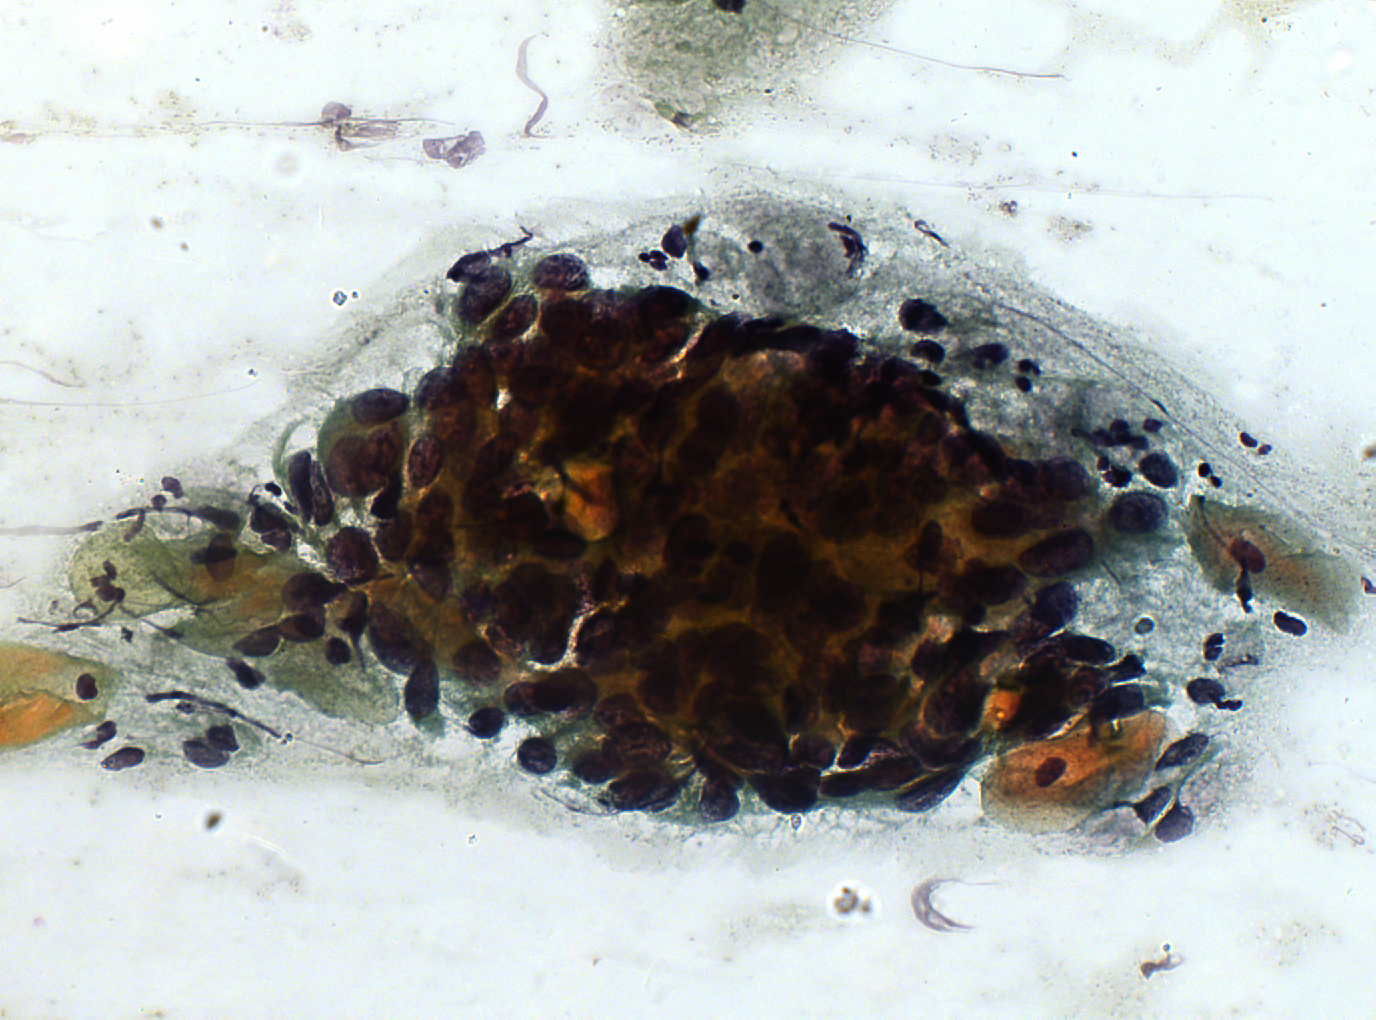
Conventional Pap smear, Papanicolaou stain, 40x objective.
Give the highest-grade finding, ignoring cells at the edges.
High-grade (ASC-H or worse).
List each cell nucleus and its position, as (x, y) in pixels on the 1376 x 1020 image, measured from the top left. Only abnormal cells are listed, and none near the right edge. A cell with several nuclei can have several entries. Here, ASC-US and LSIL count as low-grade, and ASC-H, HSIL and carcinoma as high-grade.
1. High-grade: (554, 267)
2. High-grade: (482, 290)
3. High-grade: (673, 303)
4. High-grade: (527, 311)
5. High-grade: (765, 328)
6. High-grade: (798, 335)
7. High-grade: (668, 342)
8. High-grade: (613, 343)
9. High-grade: (475, 377)
10. High-grade: (448, 381)
11. High-grade: (539, 381)
12. High-grade: (578, 389)
13. High-grade: (380, 404)
14. High-grade: (722, 408)
15. High-grade: (453, 412)
16. High-grade: (659, 413)
17. High-grade: (707, 444)
18. High-grade: (372, 455)
19. High-grade: (644, 458)
20. High-grade: (352, 464)
21. High-grade: (432, 467)
22. High-grade: (302, 480)
23. High-grade: (1079, 492)
24. High-grade: (327, 501)
25. High-grade: (443, 507)
26. High-grade: (893, 510)
27. High-grade: (1139, 511)
28. High-grade: (1005, 515)
29. High-grade: (263, 520)
30. High-grade: (390, 534)
31. High-grade: (694, 535)
32. High-grade: (443, 537)
33. High-grade: (1063, 554)
34. High-grade: (359, 556)
35. High-grade: (779, 561)
36. High-grade: (732, 569)
37. High-grade: (429, 570)
38. High-grade: (1005, 572)
39. High-grade: (529, 595)
40. High-grade: (470, 597)
41. High-grade: (829, 599)
42. High-grade: (1053, 607)
43. High-grade: (1035, 612)
44. High-grade: (358, 615)
45. High-grade: (643, 618)
46. High-grade: (562, 621)
47. High-grade: (810, 628)
48. High-grade: (407, 636)
49. High-grade: (740, 648)
50. High-grade: (690, 651)
51. High-grade: (1095, 654)
52. High-grade: (1040, 662)
53. High-grade: (485, 665)
54. High-grade: (529, 690)
55. High-grade: (563, 692)
56. High-grade: (1095, 694)
57. High-grade: (425, 700)
58. High-grade: (965, 705)
59. High-grade: (1117, 705)
60. High-grade: (947, 707)
61. High-grade: (1030, 709)
62. High-grade: (760, 714)
63. High-grade: (495, 716)
64. High-grade: (627, 719)
65. High-grade: (1039, 727)
66. High-grade: (752, 741)
67. High-grade: (854, 742)
68. High-grade: (639, 745)
69. High-grade: (818, 749)
70. High-grade: (950, 757)
71. High-grade: (543, 759)
72. High-grade: (599, 762)
73. High-grade: (720, 772)
74. High-grade: (887, 775)
75. High-grade: (650, 784)
76. High-grade: (842, 786)
77. High-grade: (792, 789)
78. High-grade: (930, 792)
79. High-grade: (717, 797)